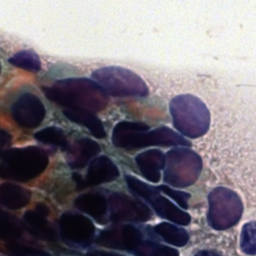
Cervical cytology (conventional smear), Papanicolaou stain.
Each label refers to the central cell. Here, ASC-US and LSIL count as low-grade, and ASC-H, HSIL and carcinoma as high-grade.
Interpretation: high-grade range, ASC-H to squamous cell carcinoma.